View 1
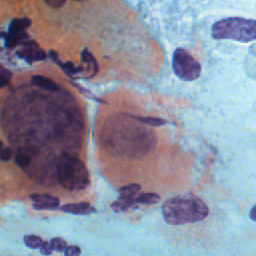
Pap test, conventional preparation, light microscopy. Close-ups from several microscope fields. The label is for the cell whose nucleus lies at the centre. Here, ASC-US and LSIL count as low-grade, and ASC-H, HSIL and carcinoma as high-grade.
Read as negative (NILM).
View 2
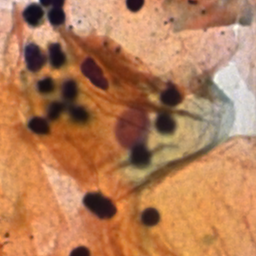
Read as negative (NILM).